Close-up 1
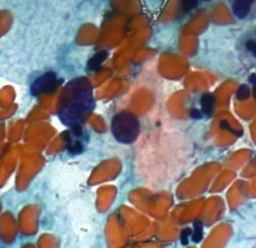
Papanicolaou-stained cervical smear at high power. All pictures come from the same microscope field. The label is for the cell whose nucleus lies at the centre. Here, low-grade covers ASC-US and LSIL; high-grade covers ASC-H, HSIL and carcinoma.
Grade: negative (NILM)
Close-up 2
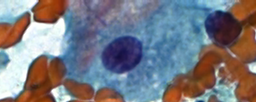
Grade: negative (NILM)
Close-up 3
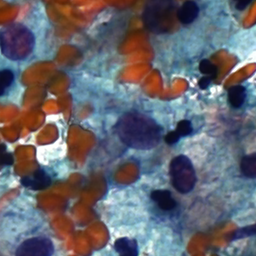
Grade: negative (NILM)
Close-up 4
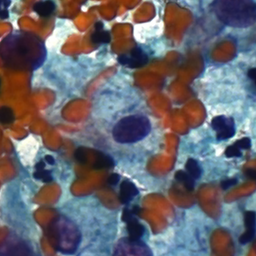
Grade: negative (NILM)
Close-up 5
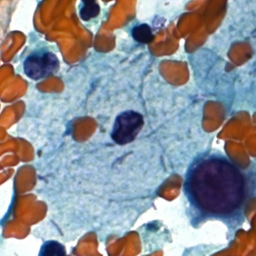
Grade: negative (NILM)